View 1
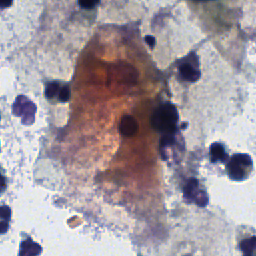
Cervical cytology (conventional smear), Papanicolaou stain.
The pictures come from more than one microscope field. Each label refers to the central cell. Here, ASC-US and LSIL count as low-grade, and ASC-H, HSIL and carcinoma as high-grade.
Seen here: negative for intraepithelial lesion or malignancy (NILM).
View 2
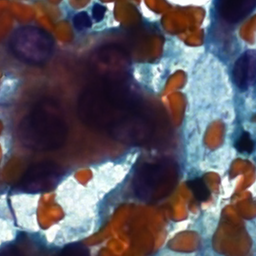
Seen here: high-grade (ASC-H or worse).
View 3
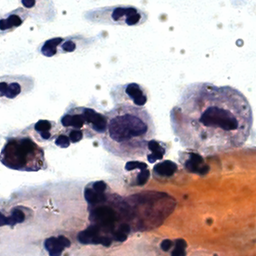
Classified as negative for intraepithelial lesion or malignancy (NILM).
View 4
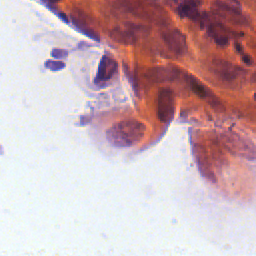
Seen here: low-grade (ASC-US or LSIL).